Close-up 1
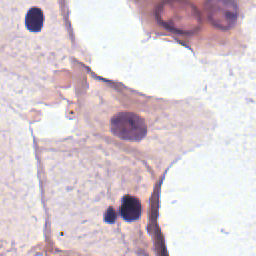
Conventional Pap smear, Papanicolaou stain, 40x objective.
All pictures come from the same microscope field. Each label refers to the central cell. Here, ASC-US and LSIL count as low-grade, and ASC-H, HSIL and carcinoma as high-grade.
Grade: negative (NILM)
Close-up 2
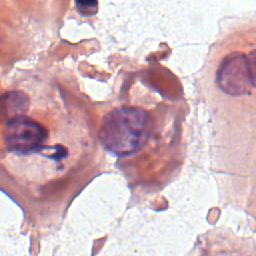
Grade: low-grade
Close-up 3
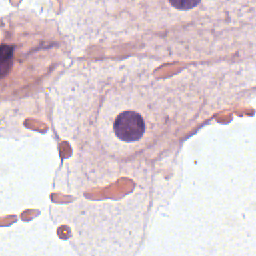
Grade: low-grade